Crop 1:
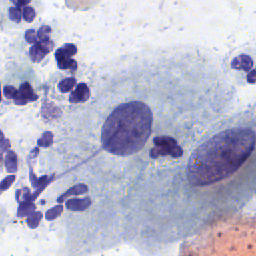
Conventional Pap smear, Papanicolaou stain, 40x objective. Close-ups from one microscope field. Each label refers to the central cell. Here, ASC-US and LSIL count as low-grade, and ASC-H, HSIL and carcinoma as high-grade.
{"grade": "low-grade"}
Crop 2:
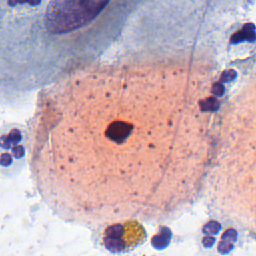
{"grade": "NILM"}